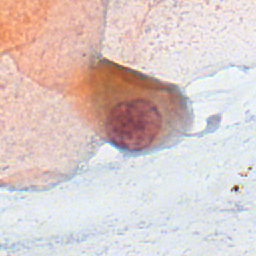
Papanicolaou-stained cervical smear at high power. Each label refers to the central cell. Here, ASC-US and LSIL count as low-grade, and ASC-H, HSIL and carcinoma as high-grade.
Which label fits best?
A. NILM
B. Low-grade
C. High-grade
B. Low-grade